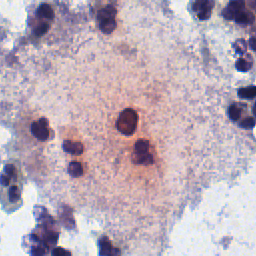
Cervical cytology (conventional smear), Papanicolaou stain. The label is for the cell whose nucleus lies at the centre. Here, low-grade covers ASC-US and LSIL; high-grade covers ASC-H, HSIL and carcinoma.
Grade: NILM